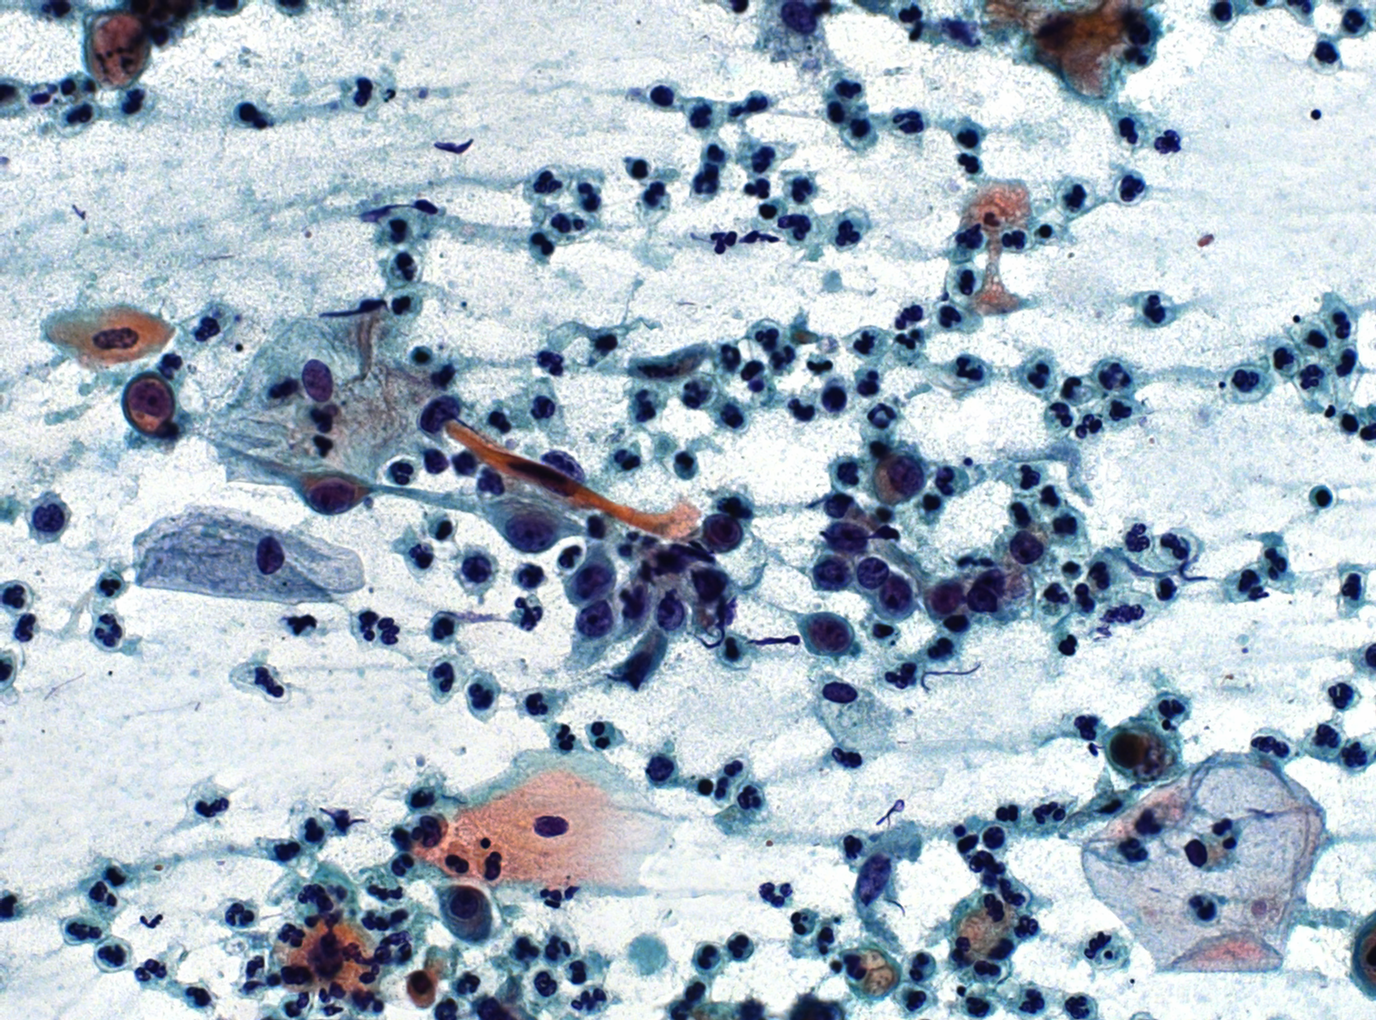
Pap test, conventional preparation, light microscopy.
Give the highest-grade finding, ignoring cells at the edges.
High-grade (ASC-H or worse).
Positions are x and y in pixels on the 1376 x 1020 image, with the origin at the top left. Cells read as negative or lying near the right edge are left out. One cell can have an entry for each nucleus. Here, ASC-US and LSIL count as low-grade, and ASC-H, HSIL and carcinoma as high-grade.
High-grade squamous abnormality (ASC-H, HSIL or carcinoma): x=148, y=396; x=440, y=409; x=539, y=471; x=908, y=475; x=332, y=497; x=724, y=531; x=532, y=533; x=847, y=545; x=1024, y=550; x=832, y=571; x=872, y=573; x=589, y=578; x=900, y=595; x=950, y=596; x=988, y=600; x=670, y=609; x=603, y=618; x=825, y=634; x=1147, y=757; x=877, y=879; x=463, y=903
Low-grade range, ASC-US to LSIL: x=805, y=18; x=115, y=339; x=841, y=691